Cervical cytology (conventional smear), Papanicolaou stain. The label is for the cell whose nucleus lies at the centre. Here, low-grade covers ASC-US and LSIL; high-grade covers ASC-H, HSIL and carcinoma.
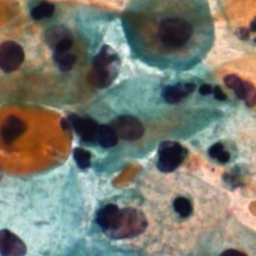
Grade: negative for intraepithelial lesion or malignancy (NILM)